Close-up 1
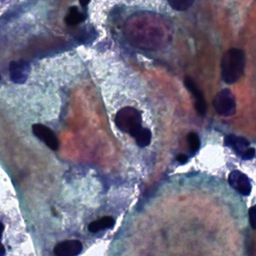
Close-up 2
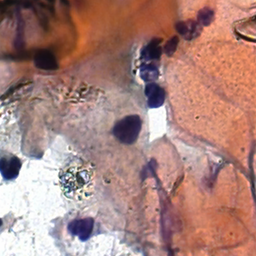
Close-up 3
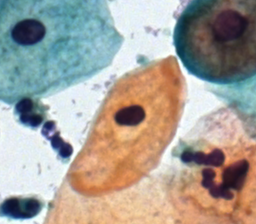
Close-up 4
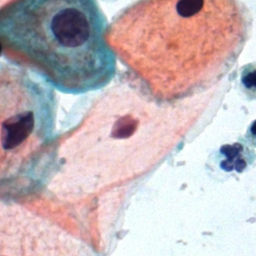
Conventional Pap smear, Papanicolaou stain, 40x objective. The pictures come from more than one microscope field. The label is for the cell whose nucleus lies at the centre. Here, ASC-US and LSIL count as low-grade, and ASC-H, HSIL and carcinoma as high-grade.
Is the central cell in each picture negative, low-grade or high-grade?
Close-up 1: negative for intraepithelial lesion or malignancy (NILM)
Close-up 2: negative for intraepithelial lesion or malignancy (NILM)
Close-up 3: negative for intraepithelial lesion or malignancy (NILM)
Close-up 4: negative for intraepithelial lesion or malignancy (NILM)